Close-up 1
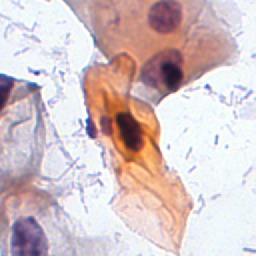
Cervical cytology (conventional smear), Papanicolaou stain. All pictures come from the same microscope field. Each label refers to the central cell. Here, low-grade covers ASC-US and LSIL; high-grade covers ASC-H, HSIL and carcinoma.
Interpretation: low-grade range, ASC-US to LSIL.
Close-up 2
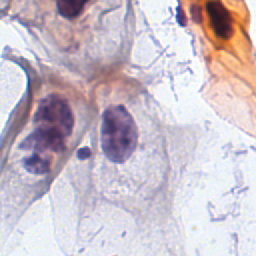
Low-grade range, ASC-US to LSIL.